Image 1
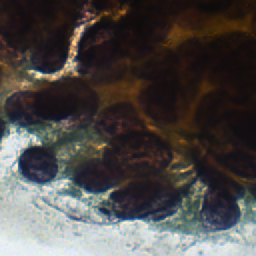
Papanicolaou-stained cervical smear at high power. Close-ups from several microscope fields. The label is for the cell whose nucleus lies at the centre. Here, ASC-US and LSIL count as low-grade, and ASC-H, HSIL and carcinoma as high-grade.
High-grade range, ASC-H to squamous cell carcinoma.
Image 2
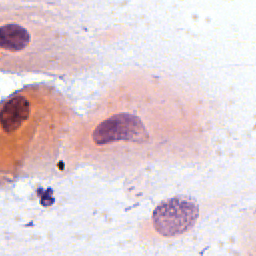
Seen here: NILM.
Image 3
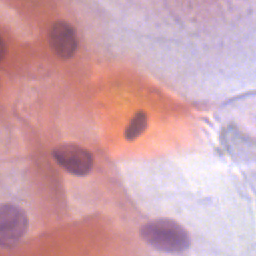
NILM.
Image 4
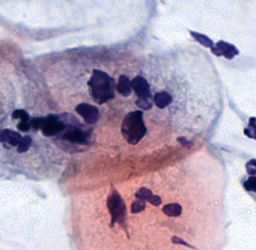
Classified as NILM.
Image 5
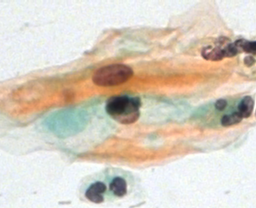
Seen here: NILM.
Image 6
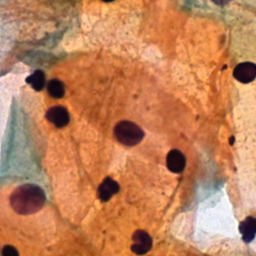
Classified as NILM.
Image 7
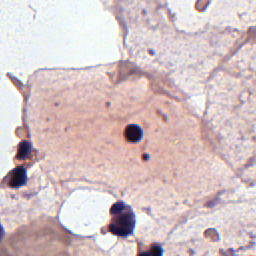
Interpretation: NILM.
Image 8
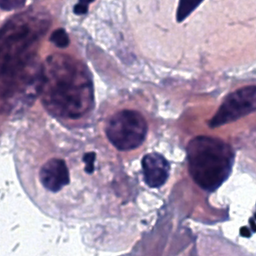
Atypical or low-grade squamous change (ASC-US or LSIL).